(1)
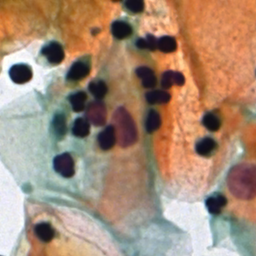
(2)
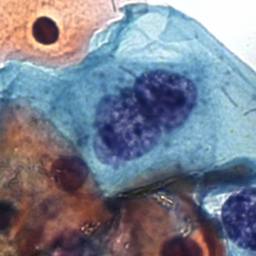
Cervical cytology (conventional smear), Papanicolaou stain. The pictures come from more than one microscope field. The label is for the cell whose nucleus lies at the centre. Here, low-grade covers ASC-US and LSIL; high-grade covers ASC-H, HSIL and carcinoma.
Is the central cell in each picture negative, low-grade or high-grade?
Image 1: negative (NILM)
Image 2: low-grade range, ASC-US to LSIL